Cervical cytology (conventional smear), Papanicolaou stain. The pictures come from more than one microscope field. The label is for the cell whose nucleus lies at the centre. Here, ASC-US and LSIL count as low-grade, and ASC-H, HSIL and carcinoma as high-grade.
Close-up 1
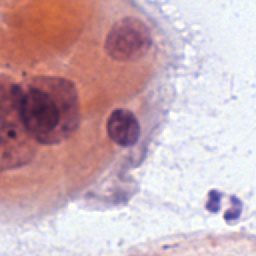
Read as NILM.
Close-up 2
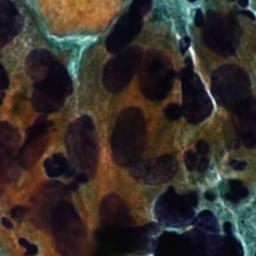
Interpretation: high-grade (ASC-H or worse).
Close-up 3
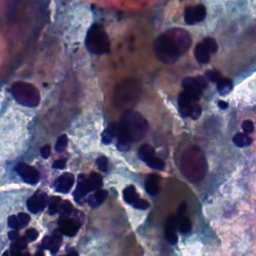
Classified as NILM.
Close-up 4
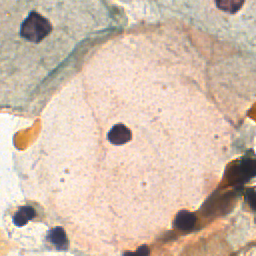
NILM.